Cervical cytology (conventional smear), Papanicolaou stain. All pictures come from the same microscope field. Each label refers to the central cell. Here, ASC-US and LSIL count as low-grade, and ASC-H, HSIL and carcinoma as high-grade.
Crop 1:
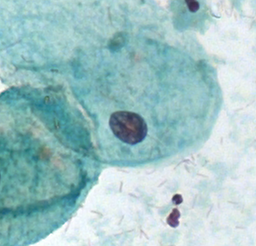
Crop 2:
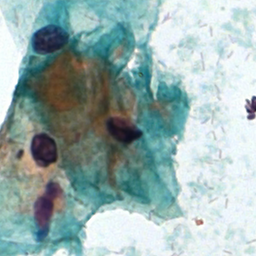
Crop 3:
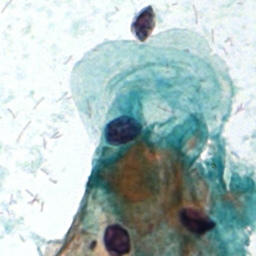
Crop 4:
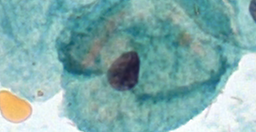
{"crop_1": "NILM", "crop_2": "NILM", "crop_3": "NILM", "crop_4": "NILM"}